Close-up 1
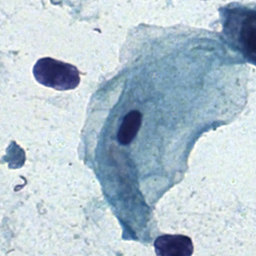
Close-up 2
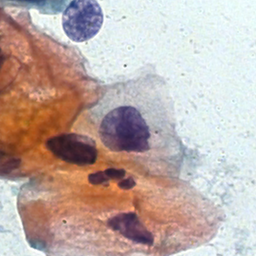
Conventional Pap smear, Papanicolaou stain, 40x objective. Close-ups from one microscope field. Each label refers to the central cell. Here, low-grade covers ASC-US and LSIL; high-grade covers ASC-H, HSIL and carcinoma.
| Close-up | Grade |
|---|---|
| 1 | negative (NILM) |
| 2 | low-grade |